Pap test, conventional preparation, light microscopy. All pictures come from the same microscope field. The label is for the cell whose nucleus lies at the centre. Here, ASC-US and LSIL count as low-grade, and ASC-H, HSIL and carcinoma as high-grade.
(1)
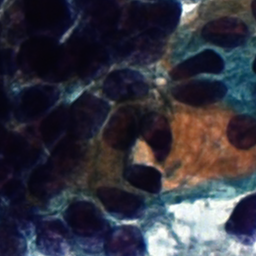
High-grade (ASC-H or worse).
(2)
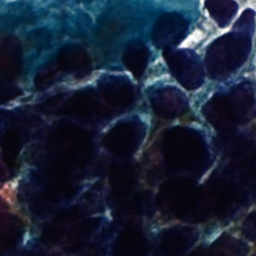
Seen here: high-grade (ASC-H or worse).
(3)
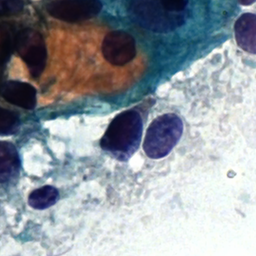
Classified as high-grade (ASC-H or worse).
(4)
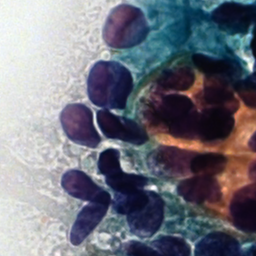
Seen here: high-grade (ASC-H or worse).
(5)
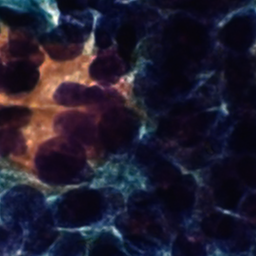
Interpretation: high-grade (ASC-H or worse).
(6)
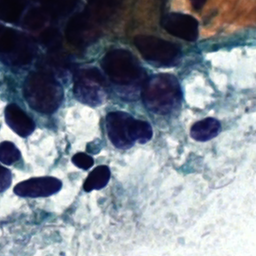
Read as high-grade (ASC-H or worse).
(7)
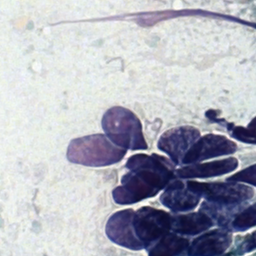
Interpretation: high-grade (ASC-H or worse).
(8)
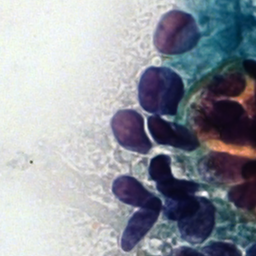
Classified as high-grade (ASC-H or worse).